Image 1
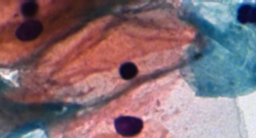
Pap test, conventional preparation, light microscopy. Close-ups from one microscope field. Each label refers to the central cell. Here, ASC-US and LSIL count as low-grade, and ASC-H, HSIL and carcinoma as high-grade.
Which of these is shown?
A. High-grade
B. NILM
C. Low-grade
B. NILM
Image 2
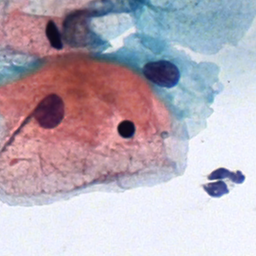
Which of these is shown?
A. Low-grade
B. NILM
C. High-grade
B. NILM